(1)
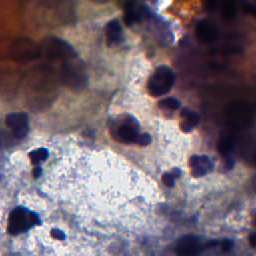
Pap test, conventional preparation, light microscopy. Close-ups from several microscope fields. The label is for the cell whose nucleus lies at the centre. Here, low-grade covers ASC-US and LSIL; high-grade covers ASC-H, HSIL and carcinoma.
Grade: negative (NILM)
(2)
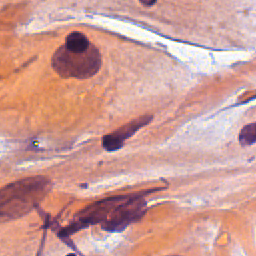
Grade: low-grade (ASC-US or LSIL)
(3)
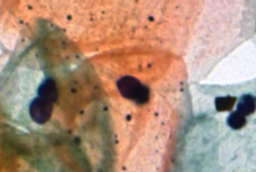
Grade: negative (NILM)
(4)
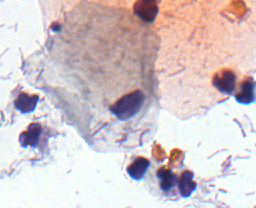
Grade: negative (NILM)
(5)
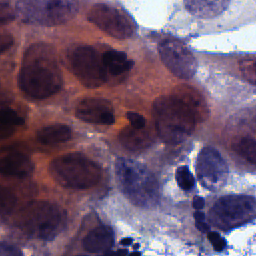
Grade: high-grade squamous abnormality (ASC-H, HSIL or carcinoma)